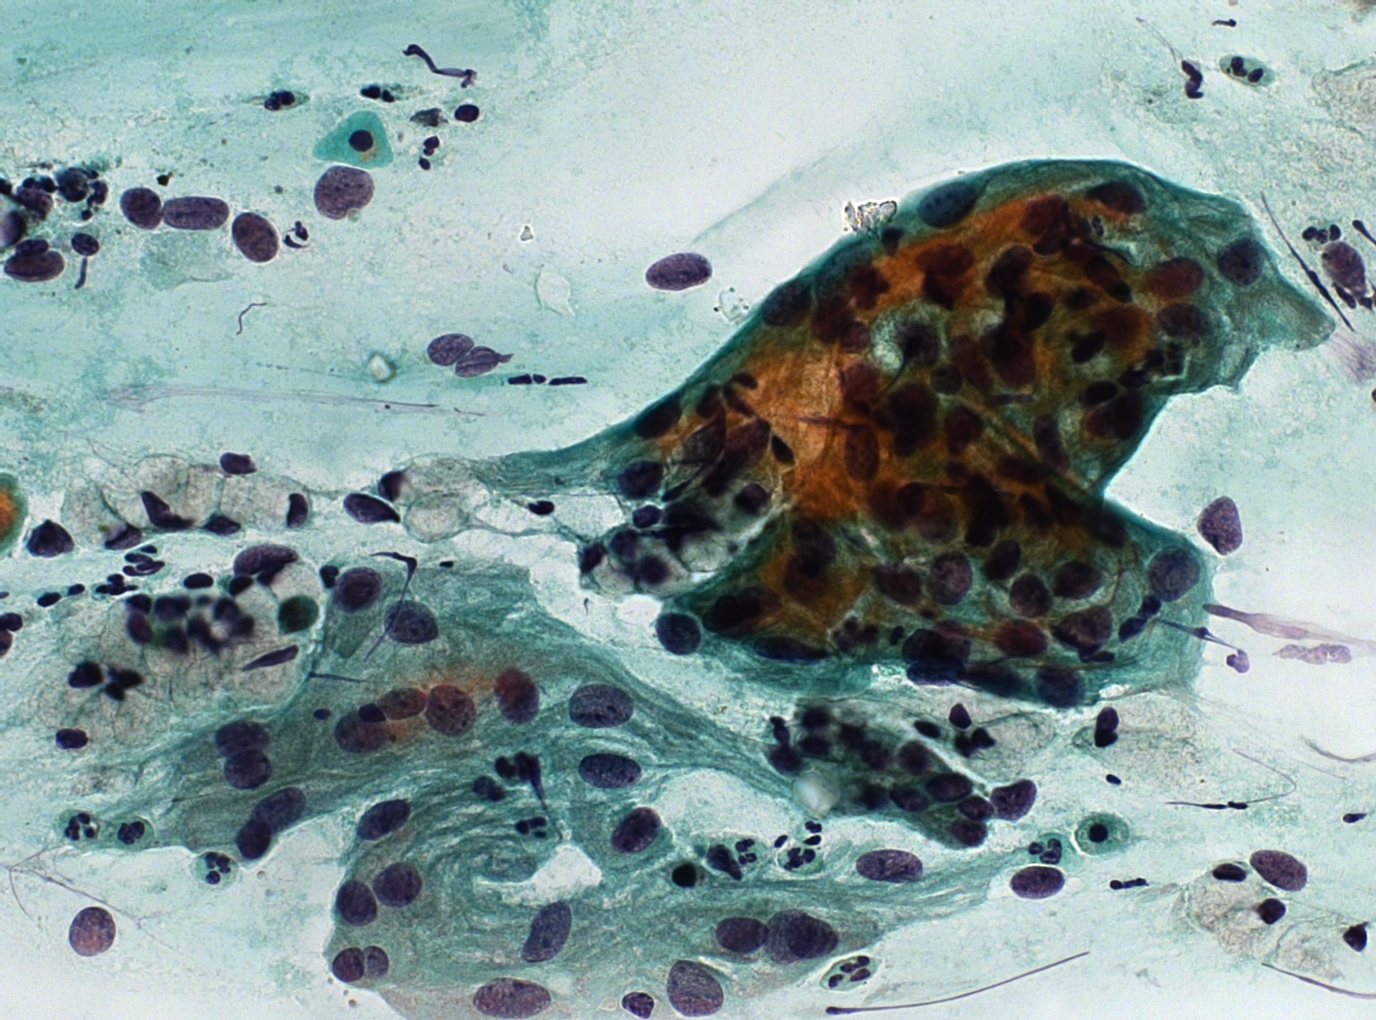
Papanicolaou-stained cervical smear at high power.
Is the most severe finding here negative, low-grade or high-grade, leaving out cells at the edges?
High-grade (ASC-H or worse).
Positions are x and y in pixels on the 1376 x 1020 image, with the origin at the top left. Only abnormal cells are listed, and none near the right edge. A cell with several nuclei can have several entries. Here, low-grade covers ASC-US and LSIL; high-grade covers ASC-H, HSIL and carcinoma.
1. High-grade: x=1125, y=198
2. High-grade: x=954, y=204
3. High-grade: x=1047, y=209
4. High-grade: x=1056, y=224
5. High-grade: x=1081, y=248
6. High-grade: x=950, y=258
7. High-grade: x=1010, y=263
8. Low-grade: x=1247, y=263
9. High-grade: x=1105, y=267
10. High-grade: x=1177, y=278
11. High-grade: x=867, y=279
12. High-grade: x=1123, y=284
13. High-grade: x=948, y=286
14. High-grade: x=785, y=299
15. High-grade: x=1031, y=308
16. High-grade: x=839, y=313
17. High-grade: x=1184, y=321
18. High-grade: x=860, y=331
19. High-grade: x=927, y=341
20. High-grade: x=1090, y=343
21. High-grade: x=999, y=344
22. High-grade: x=1022, y=359
23. High-grade: x=951, y=379
24. High-grade: x=1102, y=386
25. High-grade: x=869, y=388
26. High-grade: x=915, y=397
27. High-grade: x=663, y=413
28. High-grade: x=971, y=417
29. High-grade: x=1108, y=417
30. High-grade: x=749, y=437
31. High-grade: x=708, y=441
32. High-grade: x=1051, y=442
33. High-grade: x=863, y=448
34. High-grade: x=642, y=478
35. High-grade: x=987, y=500
36. High-grade: x=888, y=507
37. High-grade: x=939, y=515
38. High-grade: x=981, y=524
39. High-grade: x=810, y=535
40. High-grade: x=1002, y=555
41. High-grade: x=955, y=571
42. Low-grade: x=1175, y=573
43. High-grade: x=896, y=576
44. High-grade: x=1076, y=578
45. High-grade: x=810, y=580
46. Low-grade: x=357, y=587
47. High-grade: x=1028, y=589
48. High-grade: x=761, y=598
49. High-grade: x=736, y=608
50. High-grade: x=714, y=617
51. Low-grade: x=412, y=622
52. High-grade: x=1084, y=625
53. High-grade: x=1027, y=633
54. High-grade: x=682, y=634
55. High-grade: x=958, y=639
56. High-grade: x=923, y=641
57. High-grade: x=794, y=647
58. High-grade: x=935, y=672
59. Low-grade: x=511, y=684
60. High-grade: x=1067, y=684
61. Low-grade: x=404, y=697
62. Low-grade: x=520, y=701
63. Low-grade: x=601, y=703
64. Low-grade: x=449, y=709
65. Low-grade: x=365, y=728
66. Low-grade: x=245, y=733
67. Low-grade: x=249, y=767
68. Low-grade: x=616, y=771
69. High-grade: x=955, y=782
70. High-grade: x=1021, y=797
71. High-grade: x=909, y=800
72. High-grade: x=981, y=805
73. Low-grade: x=276, y=806
74. Low-grade: x=385, y=815
75. Low-grade: x=639, y=830
76. High-grade: x=971, y=833
77. Low-grade: x=254, y=837
78. Low-grade: x=885, y=867
79. Low-grade: x=401, y=879
80. Low-grade: x=358, y=903
81. Low-grade: x=550, y=933
82. Low-grade: x=737, y=934
83. Low-grade: x=783, y=936
84. Low-grade: x=814, y=939
85. Low-grade: x=377, y=960
86. Low-grade: x=348, y=963
87. Low-grade: x=696, y=989
88. Low-grade: x=516, y=1000